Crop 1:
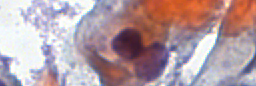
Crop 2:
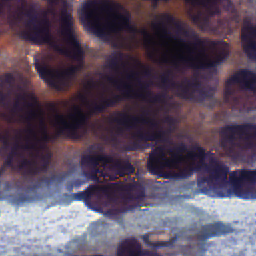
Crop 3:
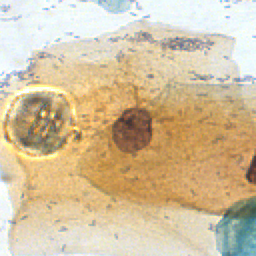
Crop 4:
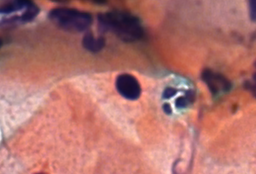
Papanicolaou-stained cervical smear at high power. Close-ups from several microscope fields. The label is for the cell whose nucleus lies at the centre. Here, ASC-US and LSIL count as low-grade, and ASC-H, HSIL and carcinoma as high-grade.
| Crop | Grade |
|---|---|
| 1 | NILM |
| 2 | high-grade squamous abnormality (ASC-H, HSIL or carcinoma) |
| 3 | NILM |
| 4 | NILM |